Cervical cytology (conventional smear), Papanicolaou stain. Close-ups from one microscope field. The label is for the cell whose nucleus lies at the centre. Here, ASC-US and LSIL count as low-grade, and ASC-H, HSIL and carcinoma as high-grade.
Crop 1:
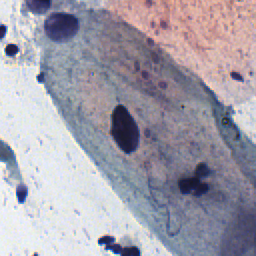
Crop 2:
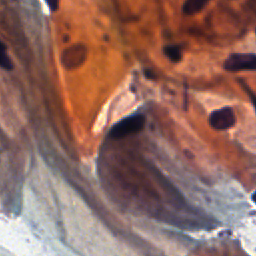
Crop 1: negative for intraepithelial lesion or malignancy (NILM)
Crop 2: negative for intraepithelial lesion or malignancy (NILM)